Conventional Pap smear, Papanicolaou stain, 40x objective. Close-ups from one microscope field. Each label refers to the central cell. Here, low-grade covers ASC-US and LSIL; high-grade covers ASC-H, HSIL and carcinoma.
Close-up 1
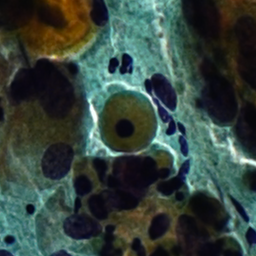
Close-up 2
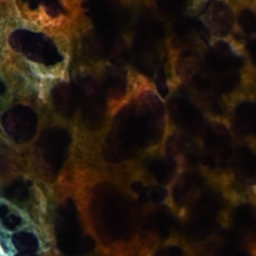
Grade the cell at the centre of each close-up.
Close-up 1: NILM
Close-up 2: high-grade (ASC-H or worse)